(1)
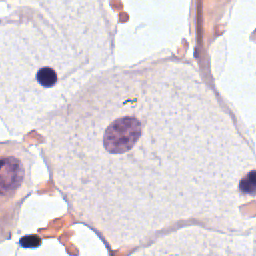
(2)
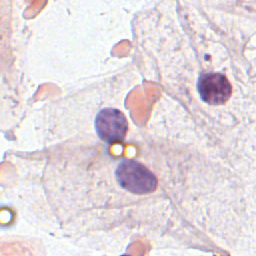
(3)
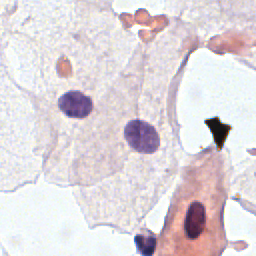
Papanicolaou-stained cervical smear at high power.
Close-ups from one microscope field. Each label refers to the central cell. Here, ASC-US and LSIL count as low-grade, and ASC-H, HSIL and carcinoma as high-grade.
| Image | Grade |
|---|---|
| 1 | negative (NILM) |
| 2 | negative (NILM) |
| 3 | negative (NILM) |